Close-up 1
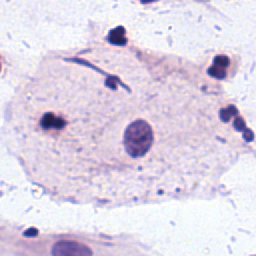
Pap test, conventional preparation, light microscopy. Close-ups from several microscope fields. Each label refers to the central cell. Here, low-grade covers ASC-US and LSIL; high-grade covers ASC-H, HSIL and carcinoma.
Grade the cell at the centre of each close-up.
Seen here: negative for intraepithelial lesion or malignancy (NILM).
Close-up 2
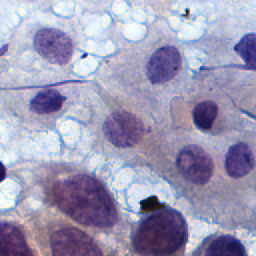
Classified as negative for intraepithelial lesion or malignancy (NILM).
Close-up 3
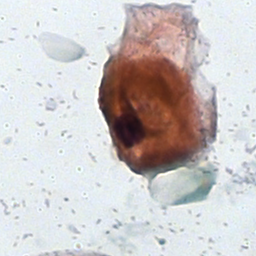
Low-grade range, ASC-US to LSIL.
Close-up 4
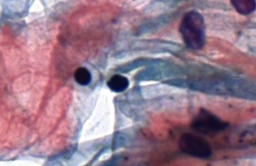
Read as negative for intraepithelial lesion or malignancy (NILM).